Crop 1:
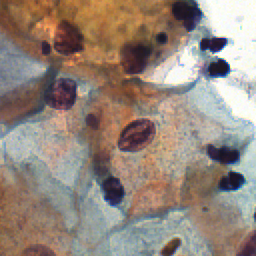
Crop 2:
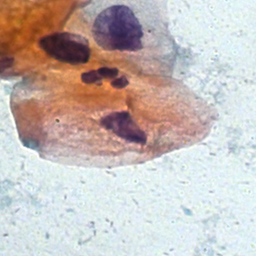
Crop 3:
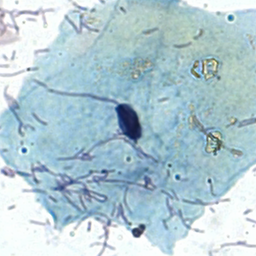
Papanicolaou-stained cervical smear at high power.
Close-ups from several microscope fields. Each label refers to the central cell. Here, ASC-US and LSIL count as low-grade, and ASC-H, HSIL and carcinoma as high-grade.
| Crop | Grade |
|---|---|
| 1 | negative for intraepithelial lesion or malignancy (NILM) |
| 2 | low-grade (ASC-US or LSIL) |
| 3 | negative for intraepithelial lesion or malignancy (NILM) |